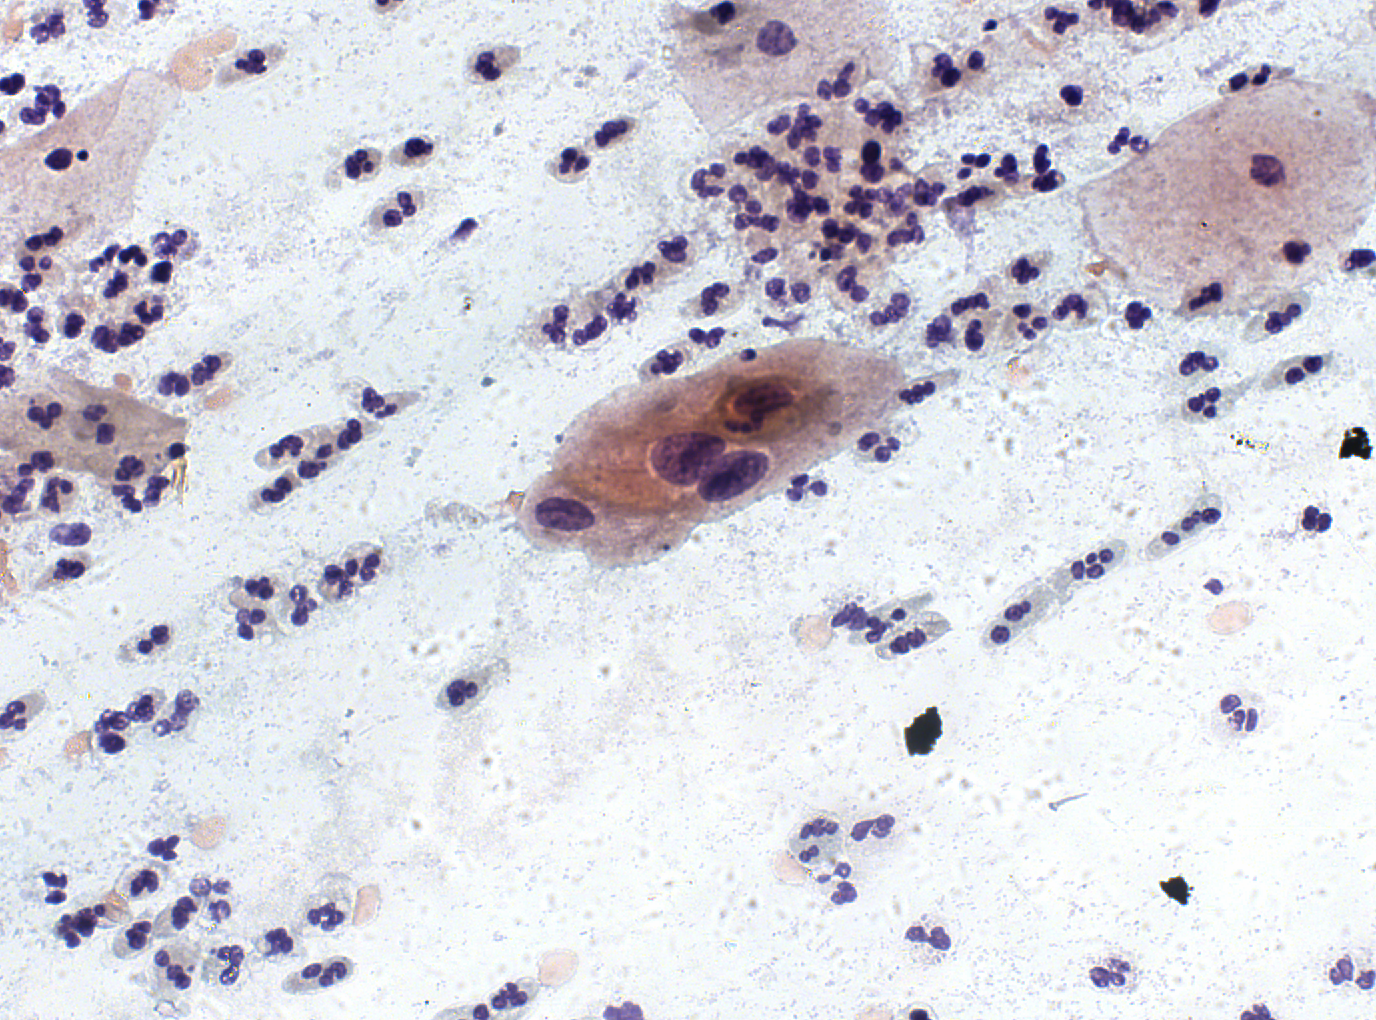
Papanicolaou-stained cervical smear at high power.
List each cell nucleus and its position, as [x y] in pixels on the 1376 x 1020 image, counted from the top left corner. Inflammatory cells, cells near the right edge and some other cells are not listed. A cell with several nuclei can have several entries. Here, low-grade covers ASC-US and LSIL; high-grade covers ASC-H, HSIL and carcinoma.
NILM at [772 38]
NILM at [64 163]
NILM at [1267 173]
Low-grade at [772 398]
Low-grade at [677 459]
Low-grade at [738 482]
Low-grade at [567 515]
Listed nuclei by grade: 4 low-grade and 3 NILM.
Most severe finding listed: low-grade range, ASC-US to LSIL.